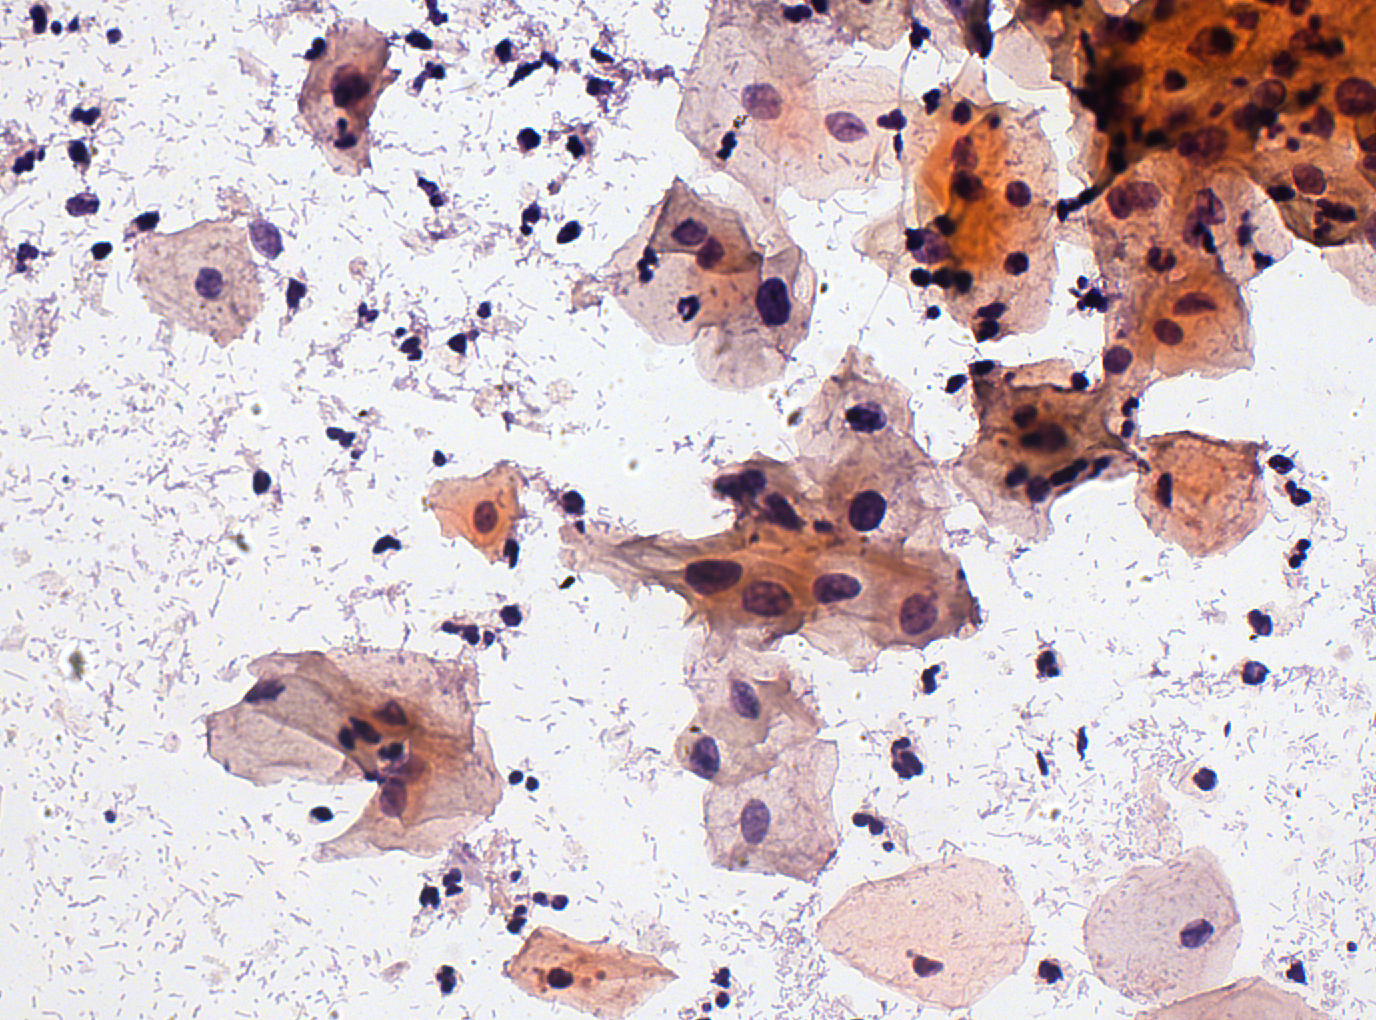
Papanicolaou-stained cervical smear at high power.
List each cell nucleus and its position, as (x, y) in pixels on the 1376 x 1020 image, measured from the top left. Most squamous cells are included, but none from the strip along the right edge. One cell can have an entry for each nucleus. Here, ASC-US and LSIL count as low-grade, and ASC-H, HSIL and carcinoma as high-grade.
1. NILM: (349, 79)
2. NILM: (762, 95)
3. NILM: (843, 124)
4. NILM: (1207, 144)
5. NILM: (967, 160)
6. NILM: (1022, 188)
7. NILM: (1154, 190)
8. NILM: (964, 192)
9. NILM: (1117, 204)
10. NILM: (1214, 205)
11. NILM: (1199, 223)
12. NILM: (699, 235)
13. NILM: (930, 242)
14. NILM: (712, 249)
15. NILM: (1022, 263)
16. NILM: (207, 280)
17. Low-grade: (778, 290)
18. NILM: (1190, 302)
19. NILM: (1175, 325)
20. NILM: (1110, 357)
21. NILM: (1030, 414)
22. Low-grade: (870, 416)
23. NILM: (1022, 468)
24. Low-grade: (750, 489)
25. NILM: (1165, 490)
26. NILM: (1037, 493)
27. Low-grade: (870, 497)
28. Low-grade: (784, 509)
29. NILM: (482, 519)
30. Low-grade: (708, 572)
31. Low-grade: (835, 577)
32. Low-grade: (755, 596)
33. Low-grade: (915, 612)
34. NILM: (273, 689)
35. NILM: (745, 695)
36. NILM: (394, 709)
37. NILM: (373, 734)
38. NILM: (710, 755)
39. NILM: (409, 767)
40. NILM: (392, 804)
41. NILM: (754, 828)
42. NILM: (1187, 933)
43. NILM: (919, 962)
44. NILM: (565, 973)
Listed nuclei by grade: 35 NILM and 9 low-grade.
Most severe finding listed: atypical or low-grade squamous change (ASC-US or LSIL).